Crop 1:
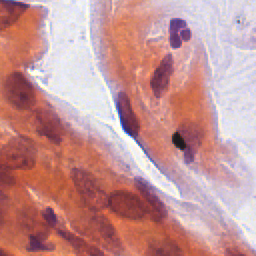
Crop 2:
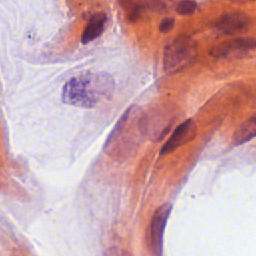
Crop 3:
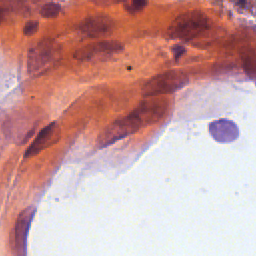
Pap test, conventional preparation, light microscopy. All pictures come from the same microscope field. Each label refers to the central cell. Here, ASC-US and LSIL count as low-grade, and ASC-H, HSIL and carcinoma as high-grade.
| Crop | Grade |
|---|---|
| 1 | atypical or low-grade squamous change (ASC-US or LSIL) |
| 2 | atypical or low-grade squamous change (ASC-US or LSIL) |
| 3 | atypical or low-grade squamous change (ASC-US or LSIL) |